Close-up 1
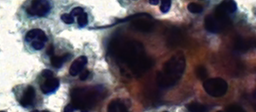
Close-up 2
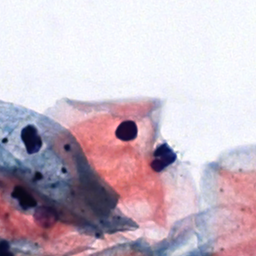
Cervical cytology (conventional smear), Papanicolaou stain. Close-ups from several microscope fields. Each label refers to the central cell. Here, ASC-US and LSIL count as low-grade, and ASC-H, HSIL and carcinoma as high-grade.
Close-up 1: high-grade range, ASC-H to squamous cell carcinoma
Close-up 2: NILM